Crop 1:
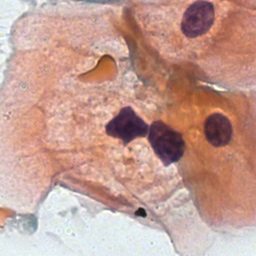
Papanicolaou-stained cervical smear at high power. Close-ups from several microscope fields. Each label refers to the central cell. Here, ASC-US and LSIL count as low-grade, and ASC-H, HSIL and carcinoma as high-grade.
Grade: low-grade range, ASC-US to LSIL
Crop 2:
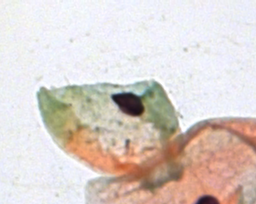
Grade: negative (NILM)
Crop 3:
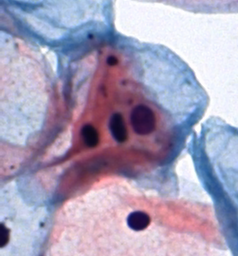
Grade: negative (NILM)
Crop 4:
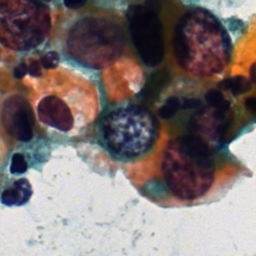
Grade: high-grade range, ASC-H to squamous cell carcinoma
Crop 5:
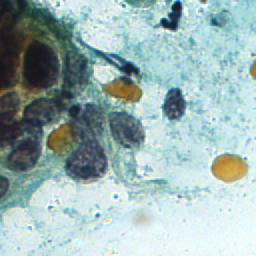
Grade: high-grade range, ASC-H to squamous cell carcinoma